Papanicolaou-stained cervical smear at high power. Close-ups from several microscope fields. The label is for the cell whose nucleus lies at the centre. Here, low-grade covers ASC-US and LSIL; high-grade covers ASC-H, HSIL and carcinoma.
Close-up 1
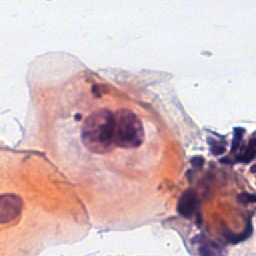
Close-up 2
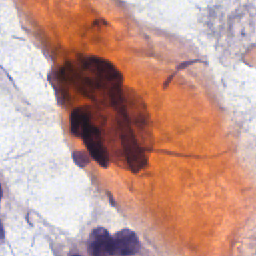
{"close-up_1": "low-grade", "close-up_2": "low-grade"}